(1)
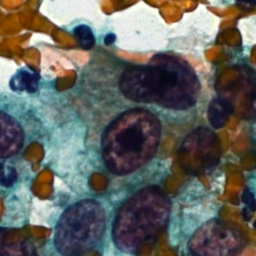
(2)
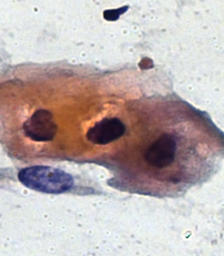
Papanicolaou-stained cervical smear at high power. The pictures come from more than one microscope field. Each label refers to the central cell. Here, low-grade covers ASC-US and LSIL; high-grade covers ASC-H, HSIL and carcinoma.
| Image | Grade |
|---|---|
| 1 | high-grade range, ASC-H to squamous cell carcinoma |
| 2 | atypical or low-grade squamous change (ASC-US or LSIL) |